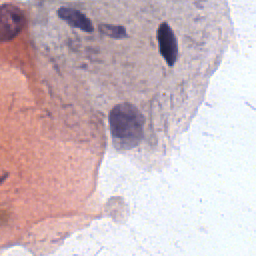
Conventional Pap smear, Papanicolaou stain, 40x objective.
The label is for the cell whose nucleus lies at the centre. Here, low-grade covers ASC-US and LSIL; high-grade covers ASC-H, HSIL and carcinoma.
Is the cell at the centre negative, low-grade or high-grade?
Read as NILM.